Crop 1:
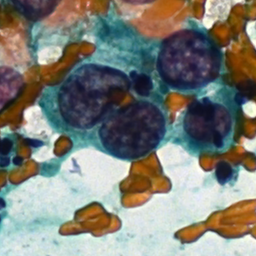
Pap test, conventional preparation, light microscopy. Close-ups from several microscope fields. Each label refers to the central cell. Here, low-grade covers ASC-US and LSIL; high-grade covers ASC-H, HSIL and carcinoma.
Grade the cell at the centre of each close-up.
Read as high-grade squamous abnormality (ASC-H, HSIL or carcinoma).
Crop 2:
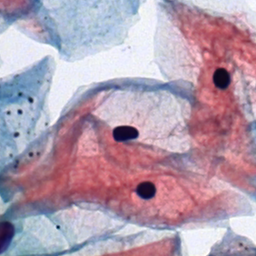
Read as NILM.
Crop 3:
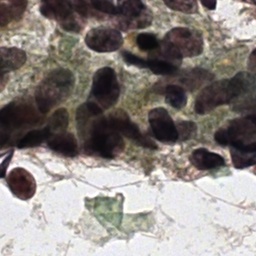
Seen here: high-grade squamous abnormality (ASC-H, HSIL or carcinoma).
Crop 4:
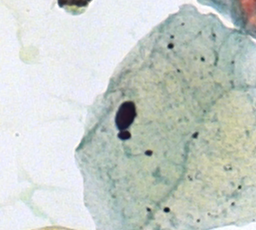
Classified as NILM.
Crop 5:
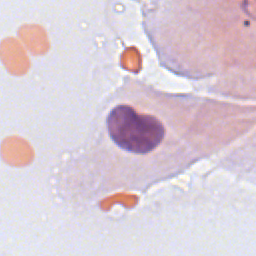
Seen here: low-grade.